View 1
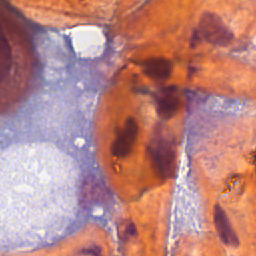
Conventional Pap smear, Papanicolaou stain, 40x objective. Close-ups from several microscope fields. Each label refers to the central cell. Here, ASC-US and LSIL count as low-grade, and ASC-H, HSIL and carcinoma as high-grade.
Grade: NILM
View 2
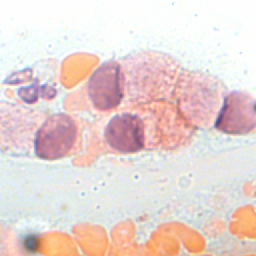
Grade: NILM